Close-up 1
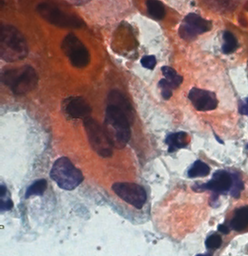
Pap test, conventional preparation, light microscopy.
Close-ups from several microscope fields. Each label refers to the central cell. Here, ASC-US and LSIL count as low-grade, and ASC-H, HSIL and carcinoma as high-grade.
Read as low-grade range, ASC-US to LSIL.
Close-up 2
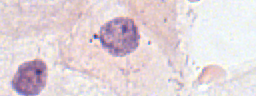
Read as negative (NILM).
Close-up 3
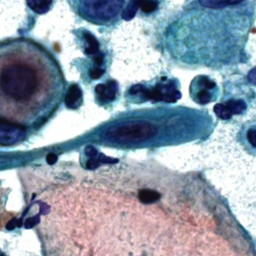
High-grade (ASC-H or worse).
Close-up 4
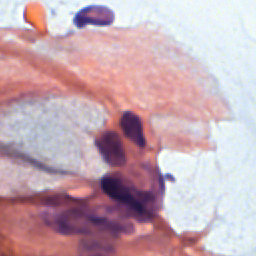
Read as negative (NILM).
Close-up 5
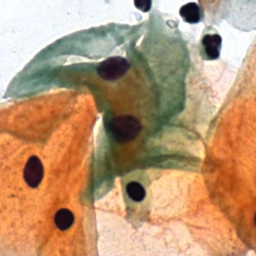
Interpretation: negative (NILM).